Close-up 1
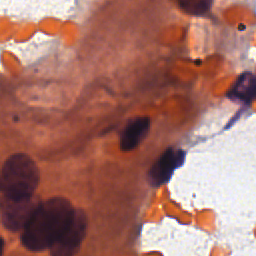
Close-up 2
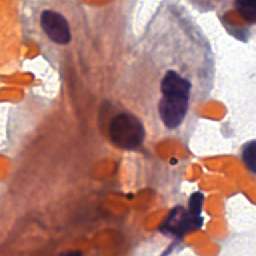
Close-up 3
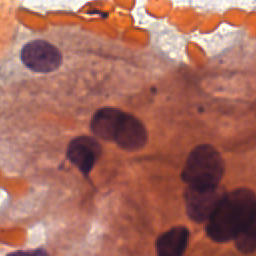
Papanicolaou-stained cervical smear at high power.
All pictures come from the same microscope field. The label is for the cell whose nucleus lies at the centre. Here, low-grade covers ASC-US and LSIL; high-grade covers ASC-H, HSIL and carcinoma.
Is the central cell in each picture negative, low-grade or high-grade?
Close-up 1: NILM
Close-up 2: NILM
Close-up 3: NILM